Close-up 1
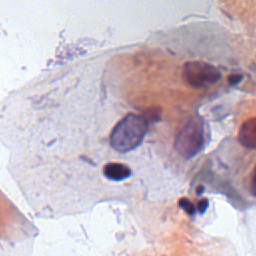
Conventional Pap smear, Papanicolaou stain, 40x objective.
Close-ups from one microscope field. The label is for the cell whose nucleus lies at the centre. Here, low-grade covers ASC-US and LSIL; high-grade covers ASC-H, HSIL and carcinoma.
Grade: low-grade (ASC-US or LSIL)
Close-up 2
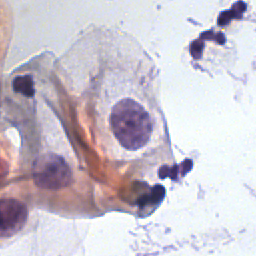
Grade: low-grade (ASC-US or LSIL)
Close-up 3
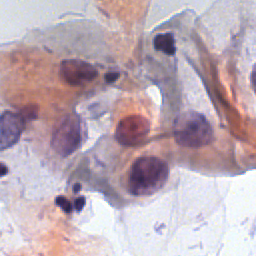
Grade: low-grade (ASC-US or LSIL)
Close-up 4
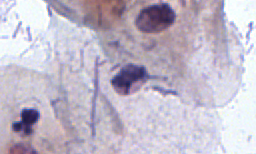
Grade: NILM
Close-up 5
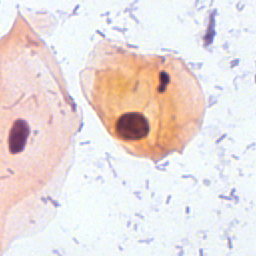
Grade: NILM
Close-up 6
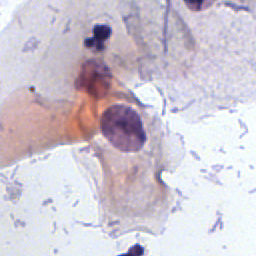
Grade: low-grade (ASC-US or LSIL)